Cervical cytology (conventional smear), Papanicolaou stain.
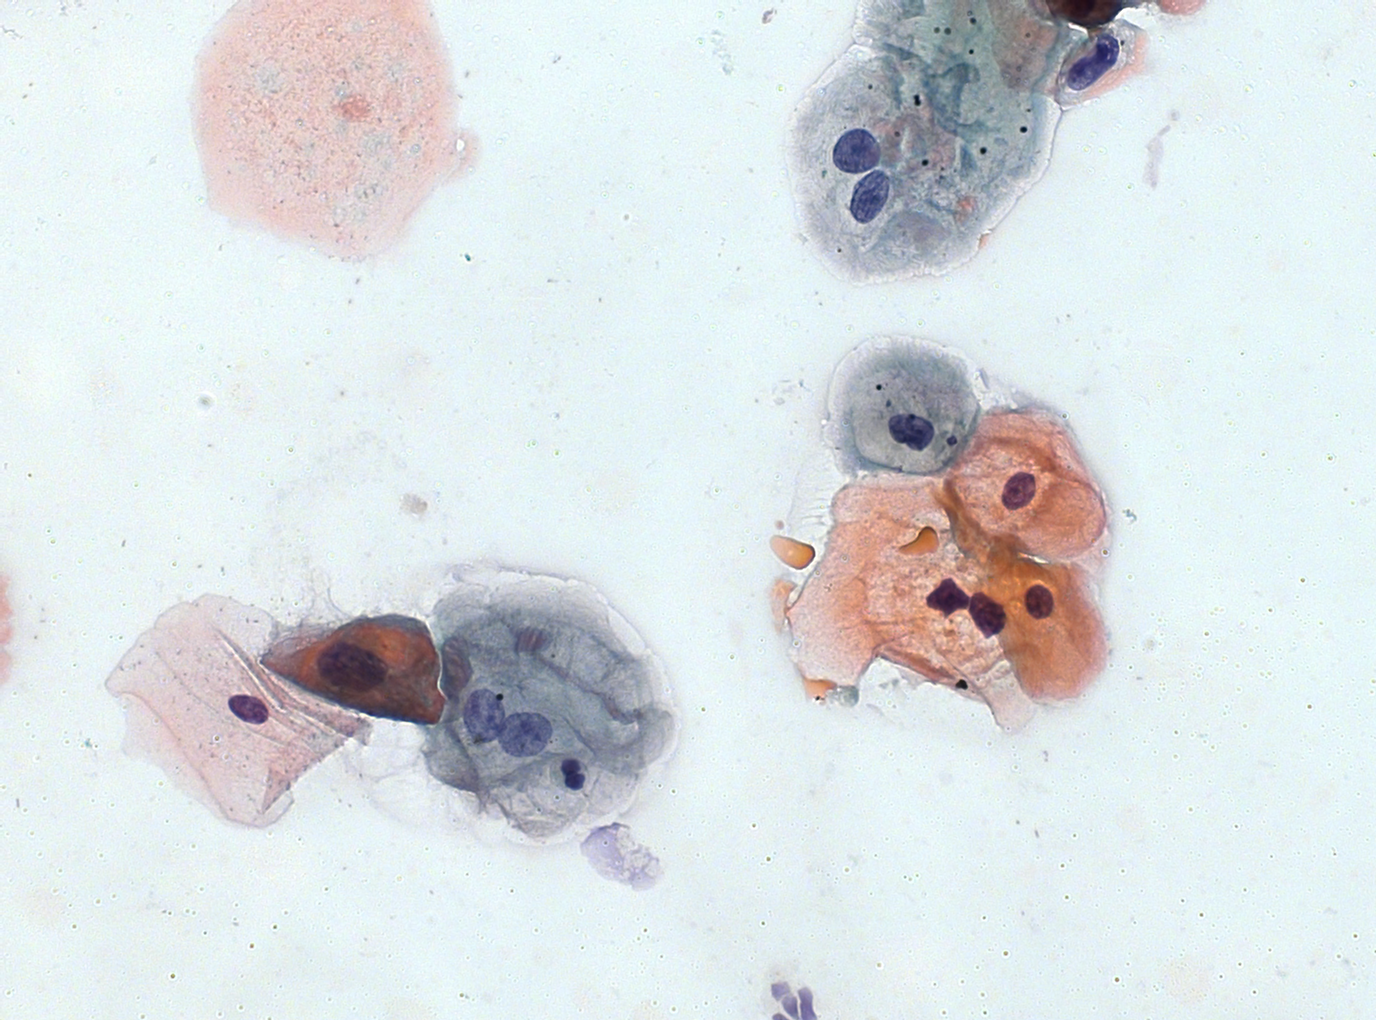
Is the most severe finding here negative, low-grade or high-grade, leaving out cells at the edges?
Low-grade range, ASC-US to LSIL.
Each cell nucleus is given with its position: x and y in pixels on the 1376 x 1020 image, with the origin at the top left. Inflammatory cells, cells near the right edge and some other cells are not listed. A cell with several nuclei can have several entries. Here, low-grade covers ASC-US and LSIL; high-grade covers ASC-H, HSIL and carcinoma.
1. Low-grade: x=1094, y=63
2. Low-grade: x=854, y=143
3. Low-grade: x=877, y=197
4. Low-grade: x=908, y=428
5. Low-grade: x=1022, y=491
6. Low-grade: x=949, y=600
7. NILM: x=1042, y=601
8. Low-grade: x=987, y=612
9. Low-grade: x=354, y=666
10. NILM: x=249, y=706
11. Low-grade: x=483, y=717
12. Low-grade: x=525, y=733